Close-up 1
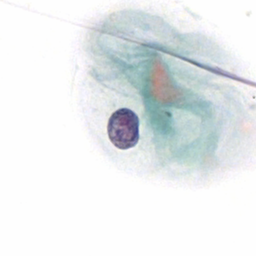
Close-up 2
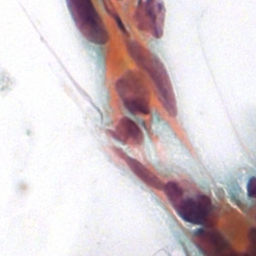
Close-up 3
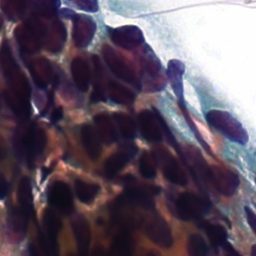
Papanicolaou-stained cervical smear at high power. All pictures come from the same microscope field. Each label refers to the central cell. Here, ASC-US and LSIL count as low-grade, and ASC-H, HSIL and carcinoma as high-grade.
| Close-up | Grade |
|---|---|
| 1 | negative (NILM) |
| 2 | high-grade range, ASC-H to squamous cell carcinoma |
| 3 | high-grade range, ASC-H to squamous cell carcinoma |